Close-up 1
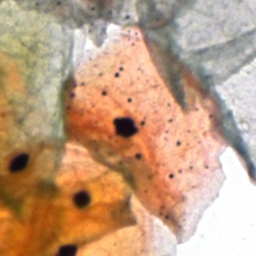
Pap test, conventional preparation, light microscopy.
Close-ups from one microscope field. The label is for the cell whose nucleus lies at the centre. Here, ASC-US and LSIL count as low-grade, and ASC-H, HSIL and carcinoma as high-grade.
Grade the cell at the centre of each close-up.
Read as NILM.
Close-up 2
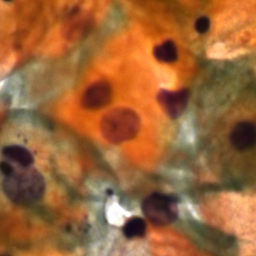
Read as NILM.
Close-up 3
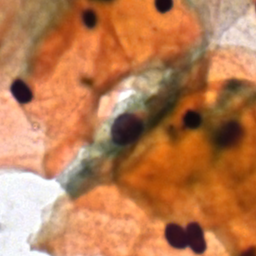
Seen here: NILM.
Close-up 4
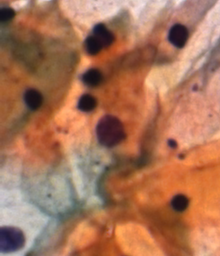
NILM.